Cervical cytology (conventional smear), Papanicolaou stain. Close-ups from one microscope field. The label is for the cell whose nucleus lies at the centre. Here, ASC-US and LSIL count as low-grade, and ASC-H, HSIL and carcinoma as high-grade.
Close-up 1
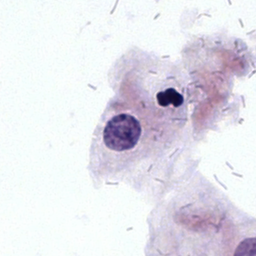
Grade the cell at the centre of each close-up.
Negative for intraepithelial lesion or malignancy (NILM).
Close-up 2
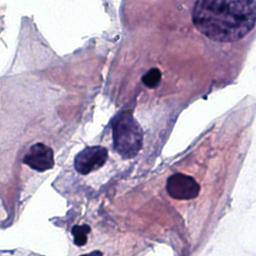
Interpretation: negative for intraepithelial lesion or malignancy (NILM).
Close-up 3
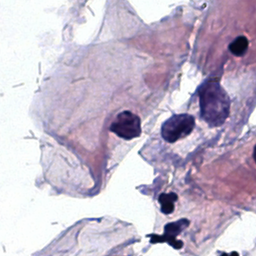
Negative for intraepithelial lesion or malignancy (NILM).
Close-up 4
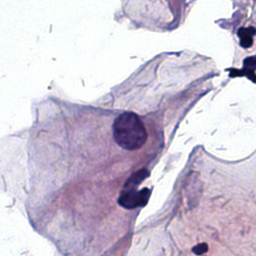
Read as negative for intraepithelial lesion or malignancy (NILM).
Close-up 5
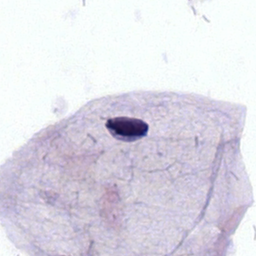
Classified as negative for intraepithelial lesion or malignancy (NILM).